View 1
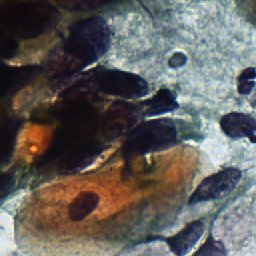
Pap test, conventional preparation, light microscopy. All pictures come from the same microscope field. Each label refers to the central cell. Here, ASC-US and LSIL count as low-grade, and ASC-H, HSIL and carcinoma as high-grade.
Grade: high-grade
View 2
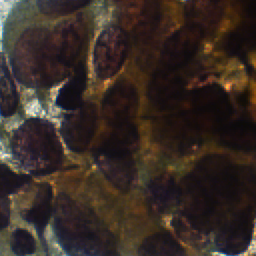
Grade: high-grade
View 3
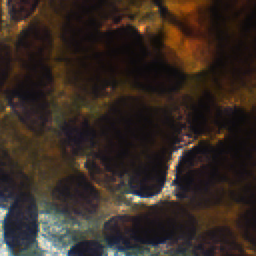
Grade: high-grade
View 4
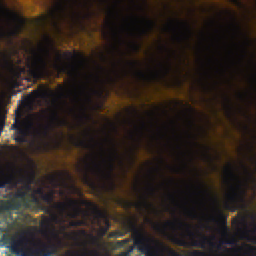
Grade: high-grade